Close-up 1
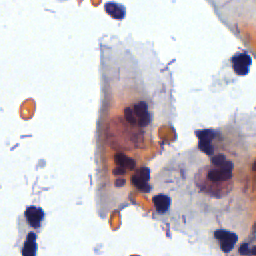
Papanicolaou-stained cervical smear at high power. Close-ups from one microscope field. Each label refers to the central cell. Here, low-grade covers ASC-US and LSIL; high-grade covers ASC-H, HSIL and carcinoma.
{"grade": "NILM"}
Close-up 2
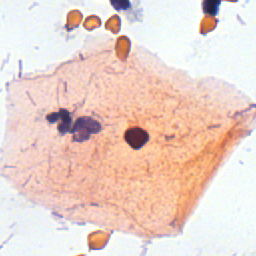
{"grade": "NILM"}